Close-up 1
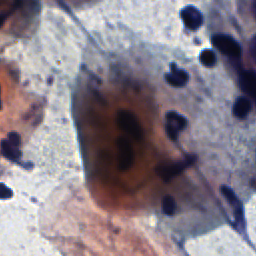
Cervical cytology (conventional smear), Papanicolaou stain.
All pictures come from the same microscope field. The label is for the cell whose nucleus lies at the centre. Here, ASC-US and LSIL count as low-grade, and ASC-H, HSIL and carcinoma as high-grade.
NILM.
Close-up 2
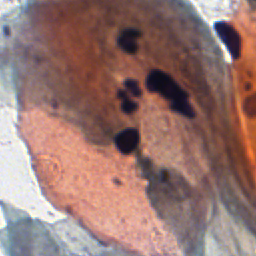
Read as NILM.
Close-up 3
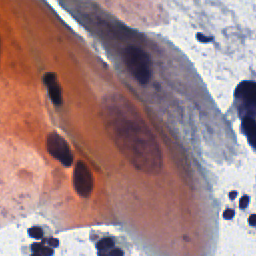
Read as low-grade range, ASC-US to LSIL.
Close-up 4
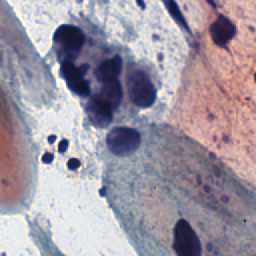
NILM.
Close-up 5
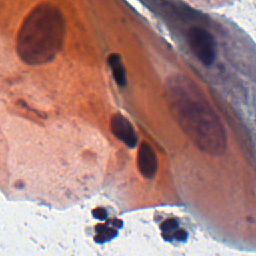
Seen here: NILM.
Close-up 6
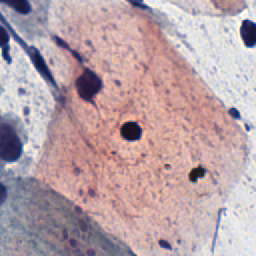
NILM.
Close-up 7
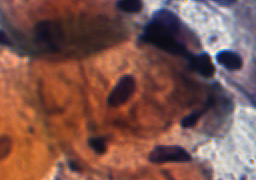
NILM.
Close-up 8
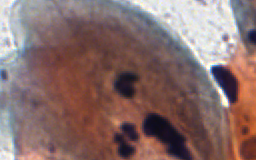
Seen here: NILM.